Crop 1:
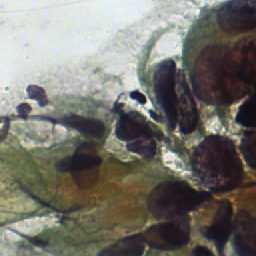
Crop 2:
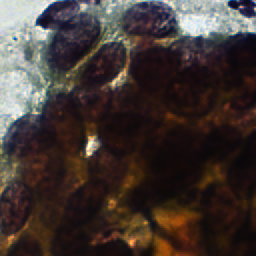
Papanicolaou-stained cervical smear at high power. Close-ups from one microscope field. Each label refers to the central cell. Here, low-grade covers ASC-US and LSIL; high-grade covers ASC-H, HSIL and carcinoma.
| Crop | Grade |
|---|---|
| 1 | high-grade (ASC-H or worse) |
| 2 | high-grade (ASC-H or worse) |